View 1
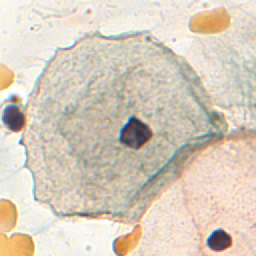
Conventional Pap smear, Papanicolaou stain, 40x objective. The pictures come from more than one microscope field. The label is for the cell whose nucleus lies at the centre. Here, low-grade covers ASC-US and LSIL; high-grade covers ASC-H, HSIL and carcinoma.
{"grade": "NILM"}
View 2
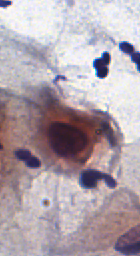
{"grade": "NILM"}
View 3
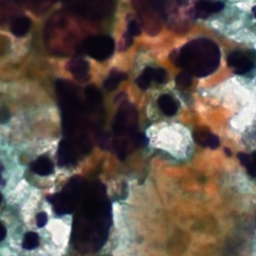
{"grade": "high-grade"}
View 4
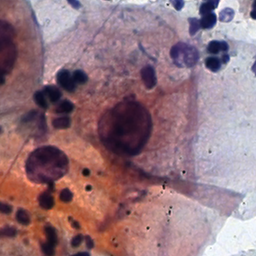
{"grade": "low-grade"}
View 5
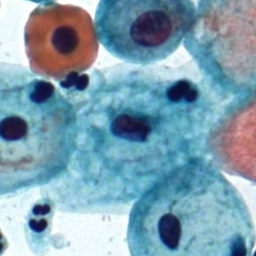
{"grade": "NILM"}
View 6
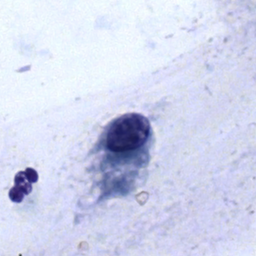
{"grade": "NILM"}
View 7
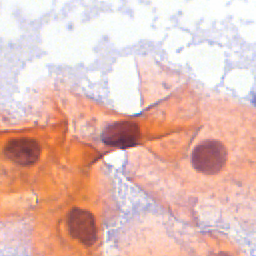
{"grade": "NILM"}
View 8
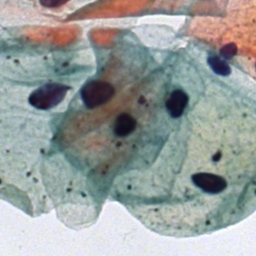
{"grade": "NILM"}